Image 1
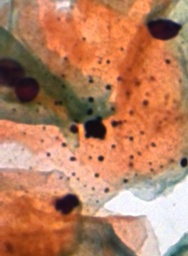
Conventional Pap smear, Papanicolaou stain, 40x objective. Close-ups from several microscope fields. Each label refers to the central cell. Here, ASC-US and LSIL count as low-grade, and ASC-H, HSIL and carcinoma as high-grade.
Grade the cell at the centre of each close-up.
Classified as negative for intraepithelial lesion or malignancy (NILM).
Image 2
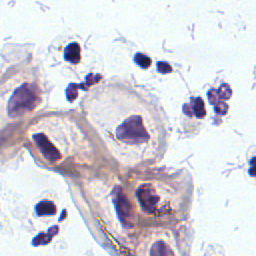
Classified as low-grade (ASC-US or LSIL).
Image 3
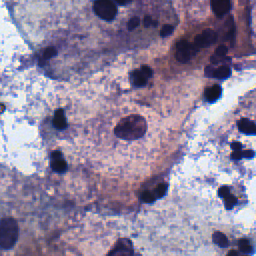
Interpretation: negative for intraepithelial lesion or malignancy (NILM).
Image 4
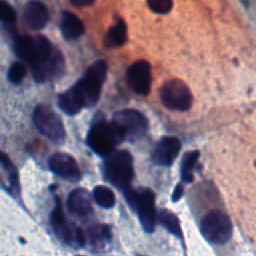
Read as negative for intraepithelial lesion or malignancy (NILM).
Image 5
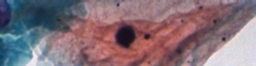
Negative for intraepithelial lesion or malignancy (NILM).
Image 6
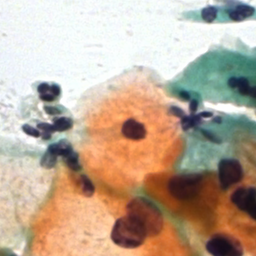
Interpretation: negative for intraepithelial lesion or malignancy (NILM).
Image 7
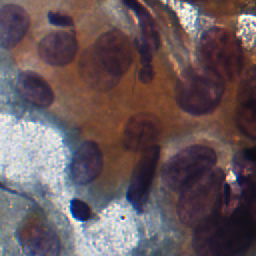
Read as low-grade (ASC-US or LSIL).
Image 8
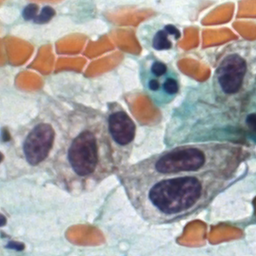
Classified as high-grade range, ASC-H to squamous cell carcinoma.